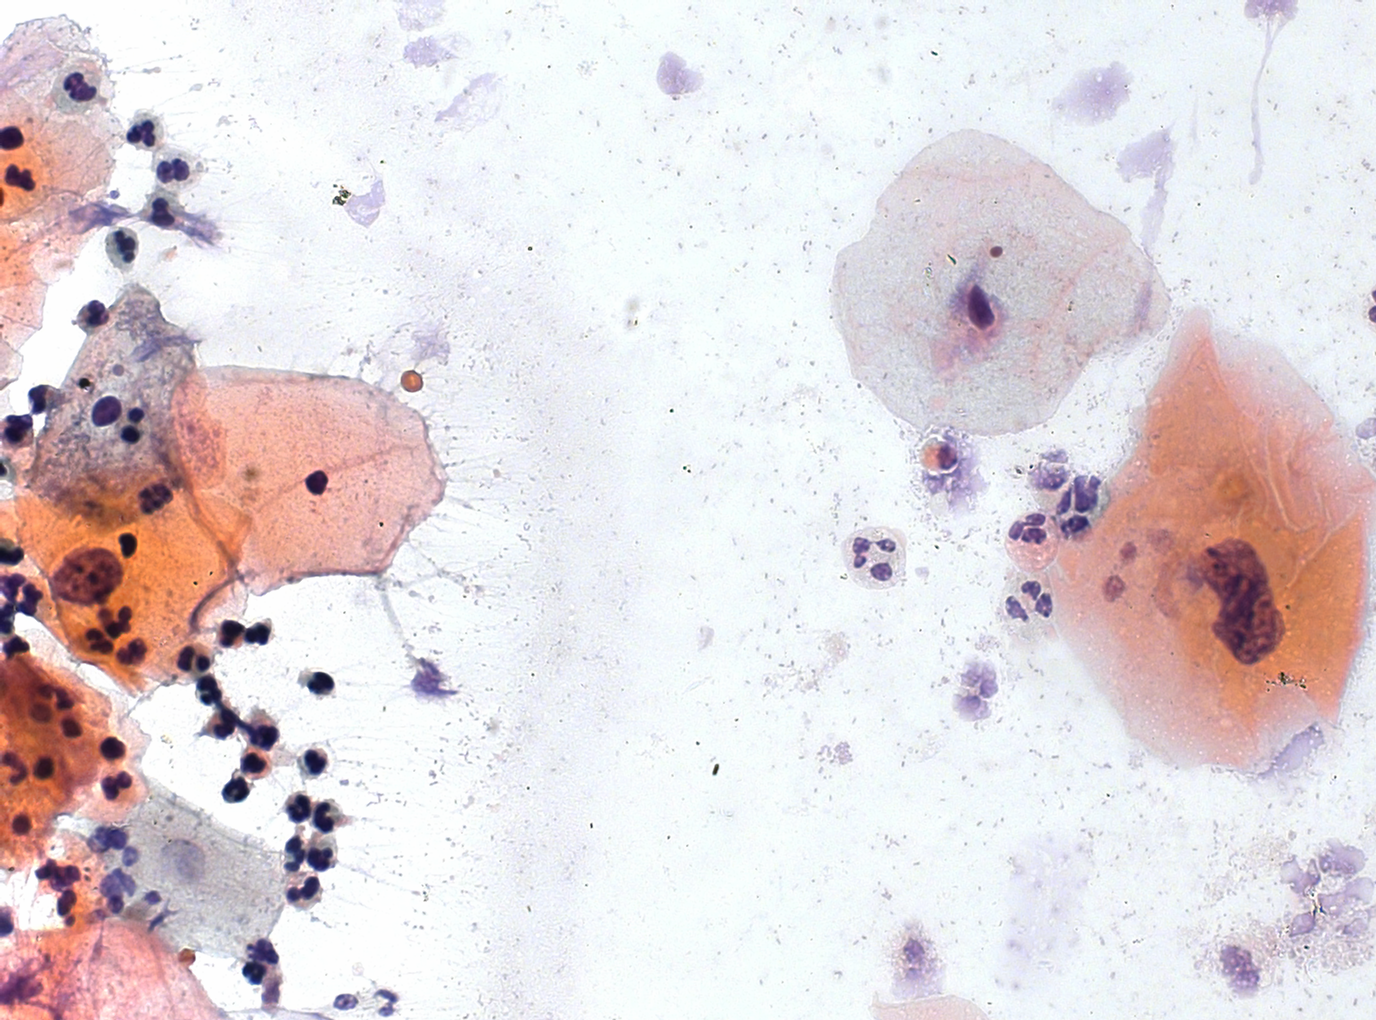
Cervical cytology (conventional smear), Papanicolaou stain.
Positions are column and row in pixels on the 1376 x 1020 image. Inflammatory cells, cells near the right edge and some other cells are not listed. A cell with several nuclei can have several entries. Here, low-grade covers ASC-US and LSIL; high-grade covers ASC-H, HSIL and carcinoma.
- column 10, row 137: NILM
- column 978, row 307: NILM
- column 104, row 407: NILM
- column 319, row 482: NILM
- column 1238, row 571: low-grade
- column 85, row 576: low-grade
- column 1253, row 625: low-grade
Highest grade among these cells: low-grade (ASC-US or LSIL).